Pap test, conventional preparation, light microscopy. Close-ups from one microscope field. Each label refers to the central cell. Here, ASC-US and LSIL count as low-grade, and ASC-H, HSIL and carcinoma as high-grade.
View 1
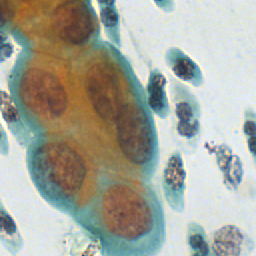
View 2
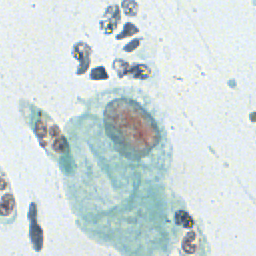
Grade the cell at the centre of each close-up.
View 1: high-grade squamous abnormality (ASC-H, HSIL or carcinoma)
View 2: low-grade (ASC-US or LSIL)